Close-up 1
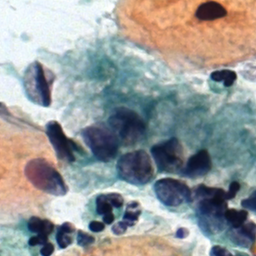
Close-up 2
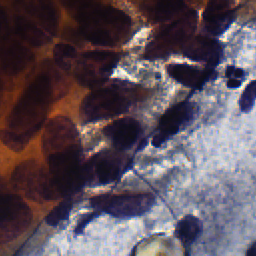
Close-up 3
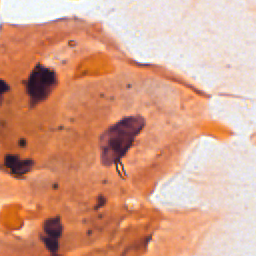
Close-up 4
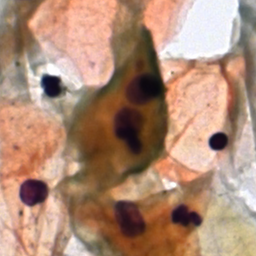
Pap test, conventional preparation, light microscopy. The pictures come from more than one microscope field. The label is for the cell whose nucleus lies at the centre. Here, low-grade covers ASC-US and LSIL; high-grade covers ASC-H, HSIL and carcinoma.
Close-up 1: negative for intraepithelial lesion or malignancy (NILM)
Close-up 2: high-grade
Close-up 3: low-grade
Close-up 4: negative for intraepithelial lesion or malignancy (NILM)